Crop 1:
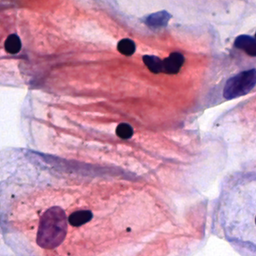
Pap test, conventional preparation, light microscopy.
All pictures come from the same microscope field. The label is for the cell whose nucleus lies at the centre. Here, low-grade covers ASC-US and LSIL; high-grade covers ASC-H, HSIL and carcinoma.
Read as negative (NILM).
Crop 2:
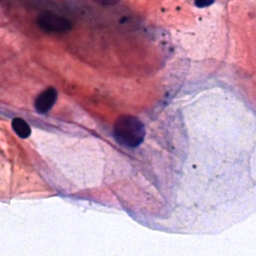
Seen here: negative (NILM).
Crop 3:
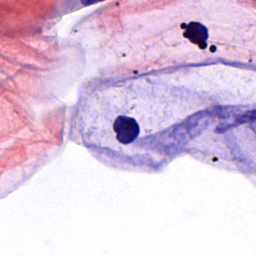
Negative (NILM).